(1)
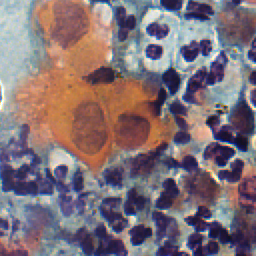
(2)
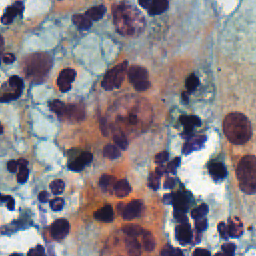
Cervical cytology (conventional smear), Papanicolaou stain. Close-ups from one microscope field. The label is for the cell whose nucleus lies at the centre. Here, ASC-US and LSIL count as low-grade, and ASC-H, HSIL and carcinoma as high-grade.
{"image_1": "NILM", "image_2": "NILM"}